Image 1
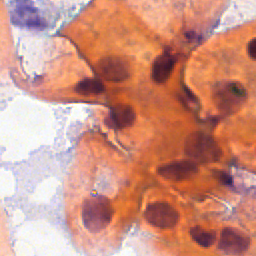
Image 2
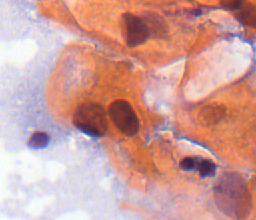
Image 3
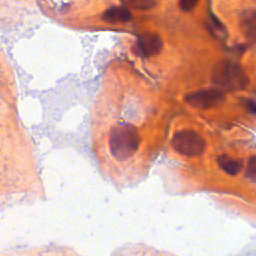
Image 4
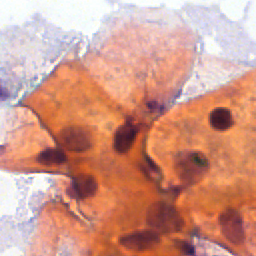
Papanicolaou-stained cervical smear at high power.
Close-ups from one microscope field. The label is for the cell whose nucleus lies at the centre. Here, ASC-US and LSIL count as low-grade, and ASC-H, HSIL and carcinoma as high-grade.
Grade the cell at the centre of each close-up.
Image 1: negative for intraepithelial lesion or malignancy (NILM)
Image 2: negative for intraepithelial lesion or malignancy (NILM)
Image 3: negative for intraepithelial lesion or malignancy (NILM)
Image 4: negative for intraepithelial lesion or malignancy (NILM)